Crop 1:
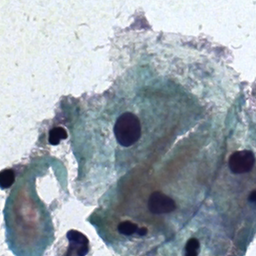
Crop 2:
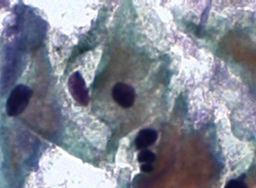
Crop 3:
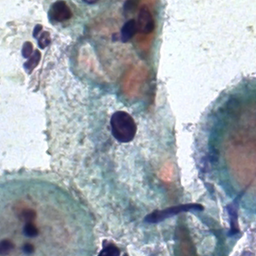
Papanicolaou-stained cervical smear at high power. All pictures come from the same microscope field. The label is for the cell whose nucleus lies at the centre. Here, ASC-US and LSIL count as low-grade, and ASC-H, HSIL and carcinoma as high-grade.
Crop 1: NILM
Crop 2: NILM
Crop 3: NILM